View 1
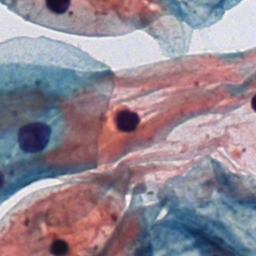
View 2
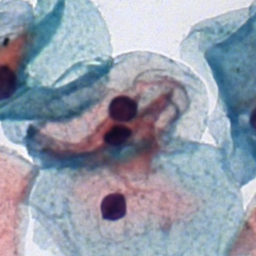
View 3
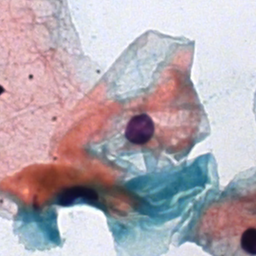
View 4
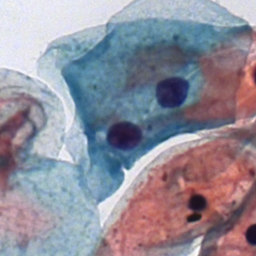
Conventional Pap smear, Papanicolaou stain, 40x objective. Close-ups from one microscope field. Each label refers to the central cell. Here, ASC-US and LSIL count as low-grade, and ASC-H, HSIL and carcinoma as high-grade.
View 1: negative (NILM)
View 2: negative (NILM)
View 3: negative (NILM)
View 4: negative (NILM)